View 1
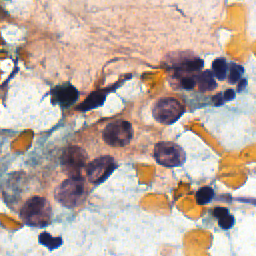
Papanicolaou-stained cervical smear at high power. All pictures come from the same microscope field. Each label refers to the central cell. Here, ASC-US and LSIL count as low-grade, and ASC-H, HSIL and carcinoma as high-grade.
Grade: NILM
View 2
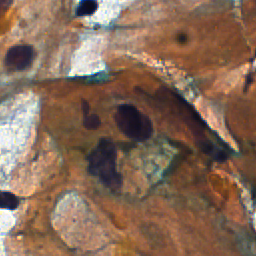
Grade: low-grade
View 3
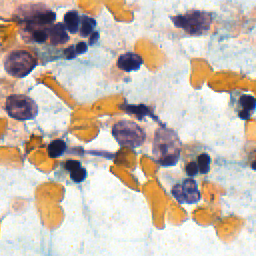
Grade: NILM
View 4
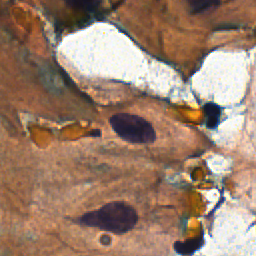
Grade: low-grade